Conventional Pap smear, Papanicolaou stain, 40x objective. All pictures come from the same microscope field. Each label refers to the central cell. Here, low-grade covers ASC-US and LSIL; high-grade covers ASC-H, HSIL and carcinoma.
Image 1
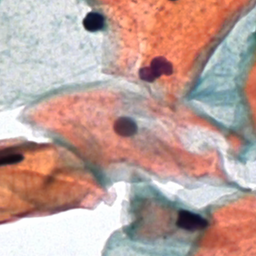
Seen here: negative (NILM).
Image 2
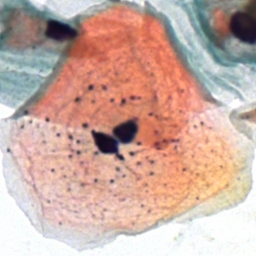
Read as negative (NILM).
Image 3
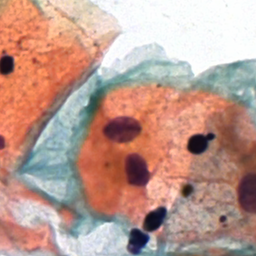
Classified as negative (NILM).
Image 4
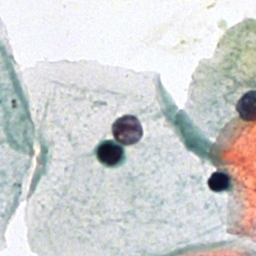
Classified as negative (NILM).
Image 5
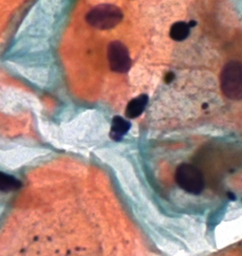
Classified as negative (NILM).